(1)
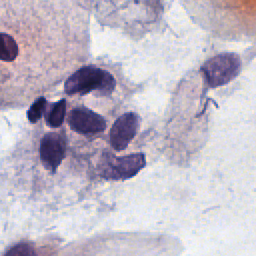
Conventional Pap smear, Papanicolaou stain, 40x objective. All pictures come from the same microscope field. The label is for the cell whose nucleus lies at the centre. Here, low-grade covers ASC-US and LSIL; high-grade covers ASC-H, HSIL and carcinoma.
Negative for intraepithelial lesion or malignancy (NILM).
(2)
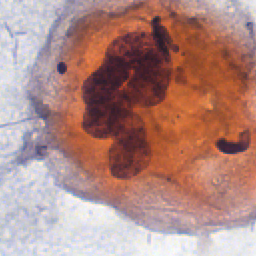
Interpretation: low-grade.
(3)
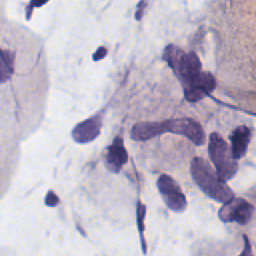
Classified as negative for intraepithelial lesion or malignancy (NILM).
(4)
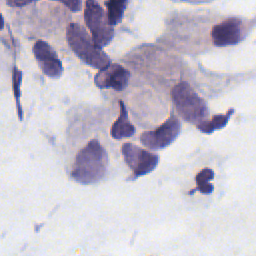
Classified as negative for intraepithelial lesion or malignancy (NILM).
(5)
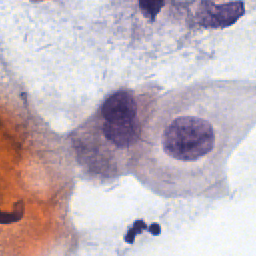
Interpretation: negative for intraepithelial lesion or malignancy (NILM).